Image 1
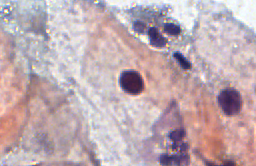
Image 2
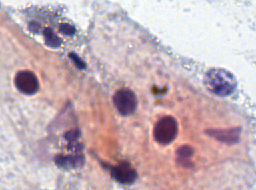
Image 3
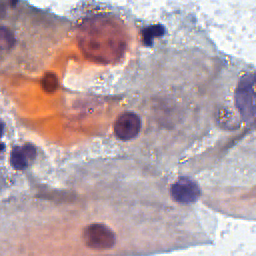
Papanicolaou-stained cervical smear at high power.
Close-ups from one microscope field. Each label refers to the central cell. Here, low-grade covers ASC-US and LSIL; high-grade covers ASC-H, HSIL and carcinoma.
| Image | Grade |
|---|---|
| 1 | NILM |
| 2 | NILM |
| 3 | NILM |